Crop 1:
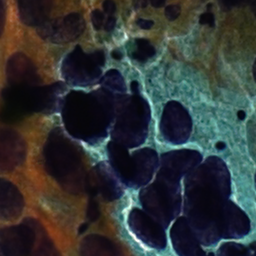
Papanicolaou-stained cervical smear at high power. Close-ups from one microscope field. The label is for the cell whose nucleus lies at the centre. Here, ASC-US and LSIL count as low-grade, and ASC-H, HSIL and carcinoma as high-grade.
High-grade.
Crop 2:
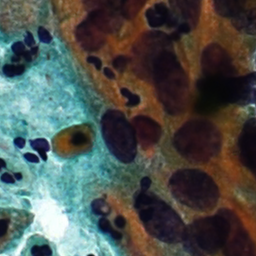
Seen here: high-grade.
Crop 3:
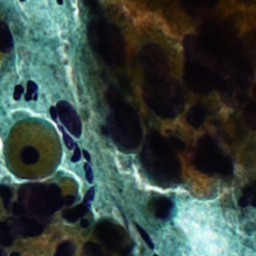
Read as high-grade.
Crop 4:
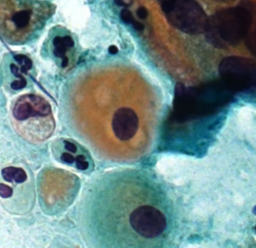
Interpretation: negative for intraepithelial lesion or malignancy (NILM).
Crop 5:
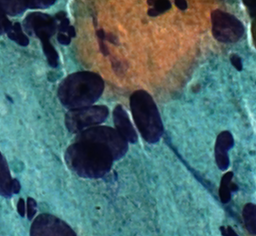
Seen here: high-grade.
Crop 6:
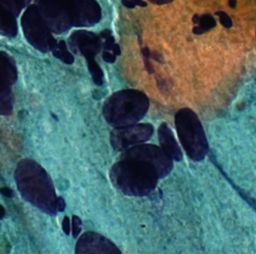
Interpretation: high-grade.